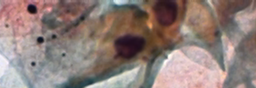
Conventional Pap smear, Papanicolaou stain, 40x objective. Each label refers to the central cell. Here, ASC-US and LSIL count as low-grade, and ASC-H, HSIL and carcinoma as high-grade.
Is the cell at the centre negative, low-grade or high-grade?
Interpretation: NILM.